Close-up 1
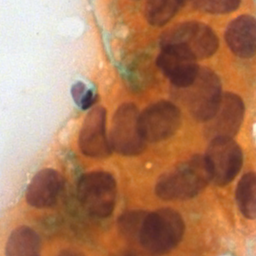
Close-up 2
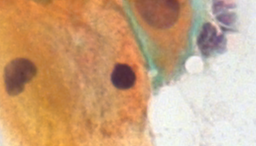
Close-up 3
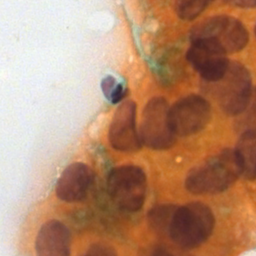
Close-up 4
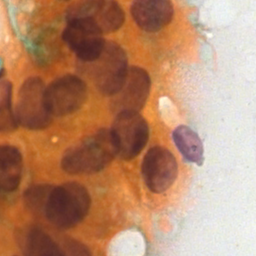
Conventional Pap smear, Papanicolaou stain, 40x objective.
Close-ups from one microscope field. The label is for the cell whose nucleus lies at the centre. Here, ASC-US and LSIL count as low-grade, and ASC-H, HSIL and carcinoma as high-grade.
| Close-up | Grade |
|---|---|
| 1 | high-grade (ASC-H or worse) |
| 2 | negative (NILM) |
| 3 | high-grade (ASC-H or worse) |
| 4 | high-grade (ASC-H or worse) |